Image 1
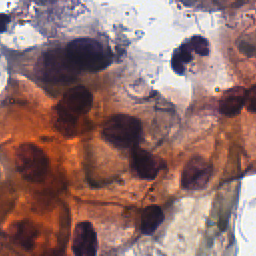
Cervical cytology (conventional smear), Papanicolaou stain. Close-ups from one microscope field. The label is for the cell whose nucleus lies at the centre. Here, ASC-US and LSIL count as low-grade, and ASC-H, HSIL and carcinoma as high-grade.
Seen here: low-grade (ASC-US or LSIL).
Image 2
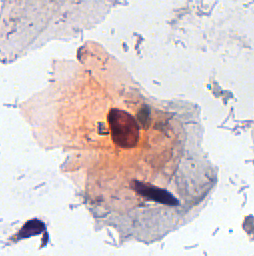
Interpretation: negative for intraepithelial lesion or malignancy (NILM).